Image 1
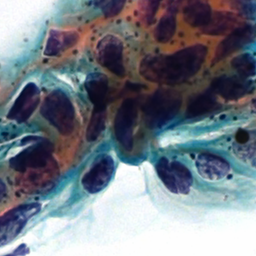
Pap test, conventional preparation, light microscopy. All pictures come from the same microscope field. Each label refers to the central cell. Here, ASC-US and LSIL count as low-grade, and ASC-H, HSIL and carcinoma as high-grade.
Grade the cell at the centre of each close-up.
Seen here: high-grade range, ASC-H to squamous cell carcinoma.
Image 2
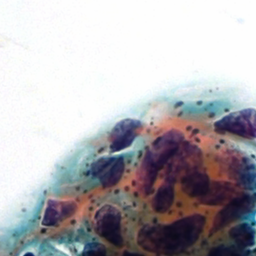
Seen here: high-grade range, ASC-H to squamous cell carcinoma.